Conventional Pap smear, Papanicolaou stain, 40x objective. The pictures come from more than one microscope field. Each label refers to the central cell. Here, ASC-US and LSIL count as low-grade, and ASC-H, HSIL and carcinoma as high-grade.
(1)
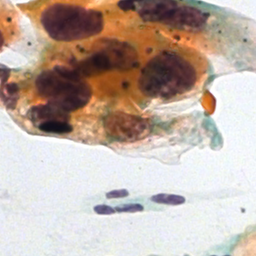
Classified as high-grade squamous abnormality (ASC-H, HSIL or carcinoma).
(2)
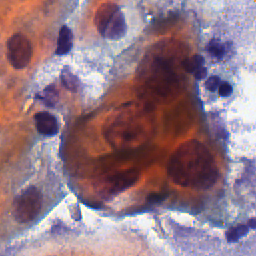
Classified as low-grade (ASC-US or LSIL).
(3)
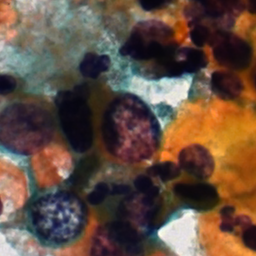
High-grade squamous abnormality (ASC-H, HSIL or carcinoma).
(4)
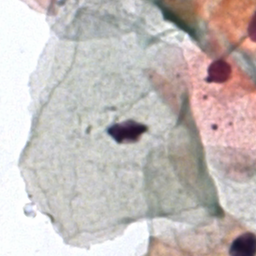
NILM.
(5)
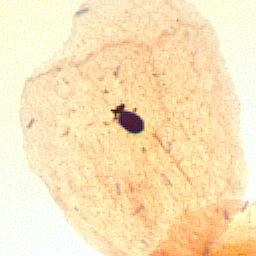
Classified as NILM.